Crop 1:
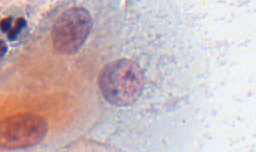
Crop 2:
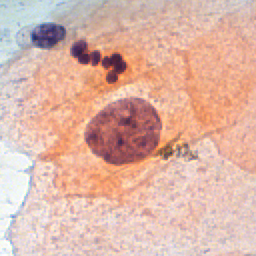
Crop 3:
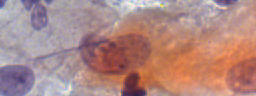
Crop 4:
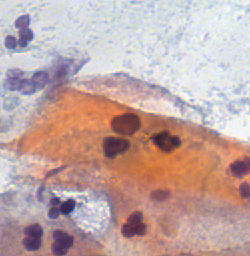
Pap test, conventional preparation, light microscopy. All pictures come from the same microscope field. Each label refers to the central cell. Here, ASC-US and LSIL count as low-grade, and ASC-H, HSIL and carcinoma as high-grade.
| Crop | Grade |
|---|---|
| 1 | negative for intraepithelial lesion or malignancy (NILM) |
| 2 | low-grade |
| 3 | negative for intraepithelial lesion or malignancy (NILM) |
| 4 | negative for intraepithelial lesion or malignancy (NILM) |